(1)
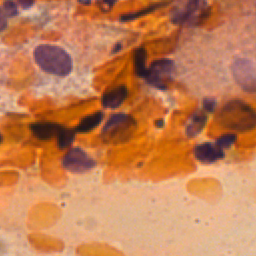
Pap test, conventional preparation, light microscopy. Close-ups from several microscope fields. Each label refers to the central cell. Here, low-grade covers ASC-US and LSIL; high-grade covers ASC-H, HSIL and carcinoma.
Interpretation: negative for intraepithelial lesion or malignancy (NILM).
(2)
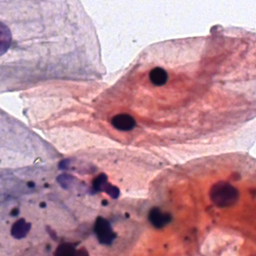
Negative for intraepithelial lesion or malignancy (NILM).
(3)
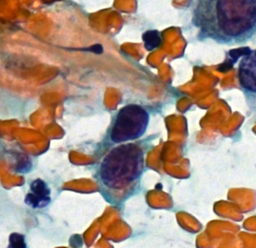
Classified as high-grade (ASC-H or worse).
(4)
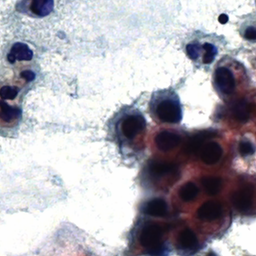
Read as high-grade (ASC-H or worse).